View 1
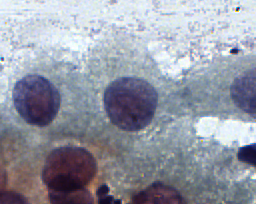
Pap test, conventional preparation, light microscopy.
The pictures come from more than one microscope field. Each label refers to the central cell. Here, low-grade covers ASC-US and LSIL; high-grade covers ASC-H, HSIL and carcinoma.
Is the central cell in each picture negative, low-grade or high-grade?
Interpretation: high-grade squamous abnormality (ASC-H, HSIL or carcinoma).
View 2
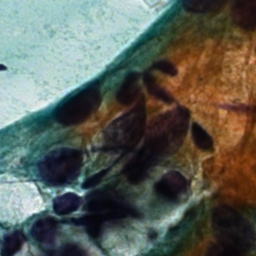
High-grade squamous abnormality (ASC-H, HSIL or carcinoma).
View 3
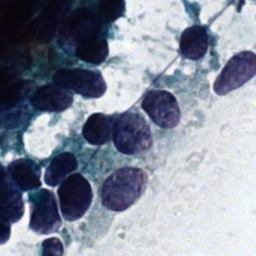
Classified as high-grade squamous abnormality (ASC-H, HSIL or carcinoma).
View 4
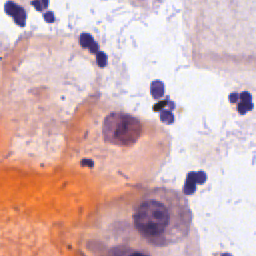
Interpretation: NILM.
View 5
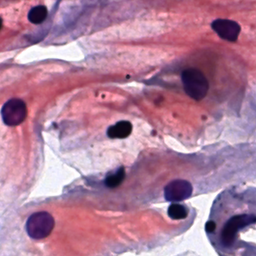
Seen here: NILM.
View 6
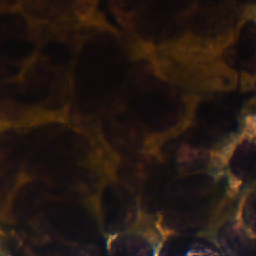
Read as high-grade squamous abnormality (ASC-H, HSIL or carcinoma).
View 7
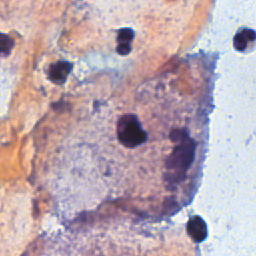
Read as NILM.
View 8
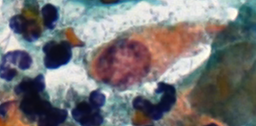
Read as high-grade squamous abnormality (ASC-H, HSIL or carcinoma).